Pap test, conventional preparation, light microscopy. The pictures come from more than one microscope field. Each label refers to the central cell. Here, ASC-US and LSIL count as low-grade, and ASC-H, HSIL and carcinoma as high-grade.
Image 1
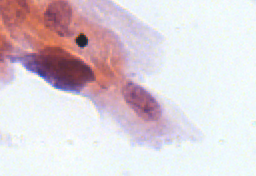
Grade: low-grade (ASC-US or LSIL)
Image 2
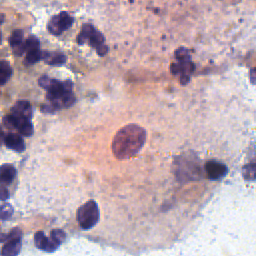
Grade: NILM
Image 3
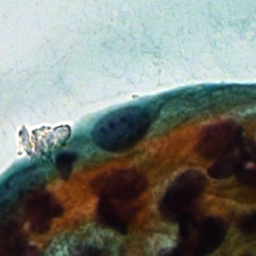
Grade: high-grade range, ASC-H to squamous cell carcinoma
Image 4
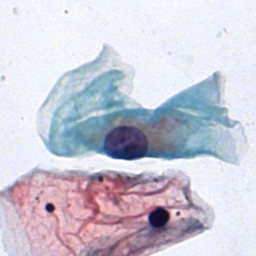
Grade: NILM
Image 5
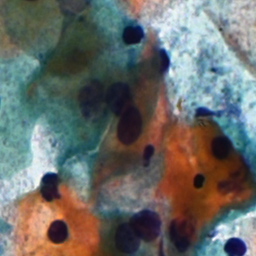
Grade: NILM
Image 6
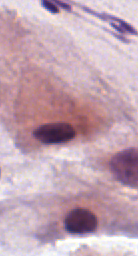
Grade: NILM